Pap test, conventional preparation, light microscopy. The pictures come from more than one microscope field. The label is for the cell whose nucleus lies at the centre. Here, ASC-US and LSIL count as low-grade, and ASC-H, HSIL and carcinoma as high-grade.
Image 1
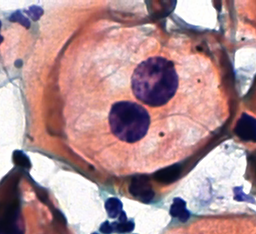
Low-grade range, ASC-US to LSIL.
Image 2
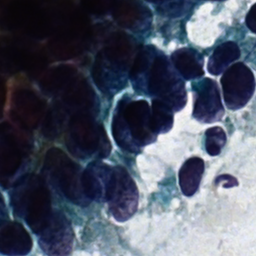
Read as high-grade squamous abnormality (ASC-H, HSIL or carcinoma).
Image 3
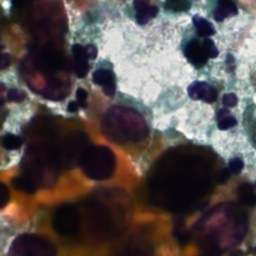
High-grade squamous abnormality (ASC-H, HSIL or carcinoma).
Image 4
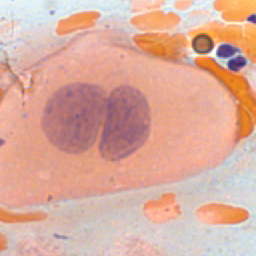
Classified as low-grade range, ASC-US to LSIL.
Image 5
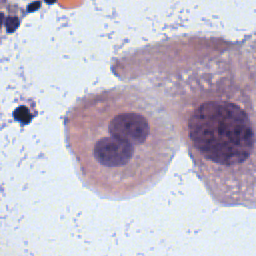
Classified as negative for intraepithelial lesion or malignancy (NILM).
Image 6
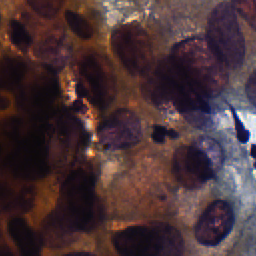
High-grade squamous abnormality (ASC-H, HSIL or carcinoma).
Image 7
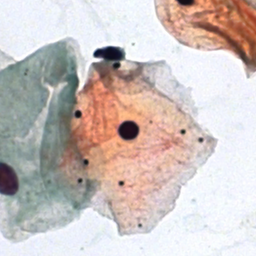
Interpretation: negative for intraepithelial lesion or malignancy (NILM).
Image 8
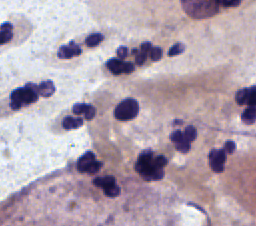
Interpretation: negative for intraepithelial lesion or malignancy (NILM).